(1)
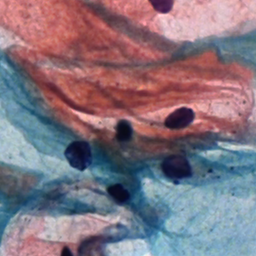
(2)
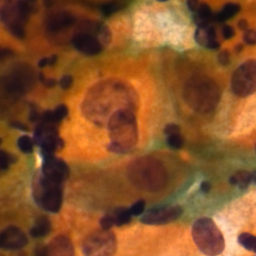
Pap test, conventional preparation, light microscopy.
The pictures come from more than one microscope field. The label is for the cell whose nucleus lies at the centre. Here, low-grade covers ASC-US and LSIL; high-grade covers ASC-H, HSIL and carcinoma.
Image 1: negative for intraepithelial lesion or malignancy (NILM)
Image 2: negative for intraepithelial lesion or malignancy (NILM)